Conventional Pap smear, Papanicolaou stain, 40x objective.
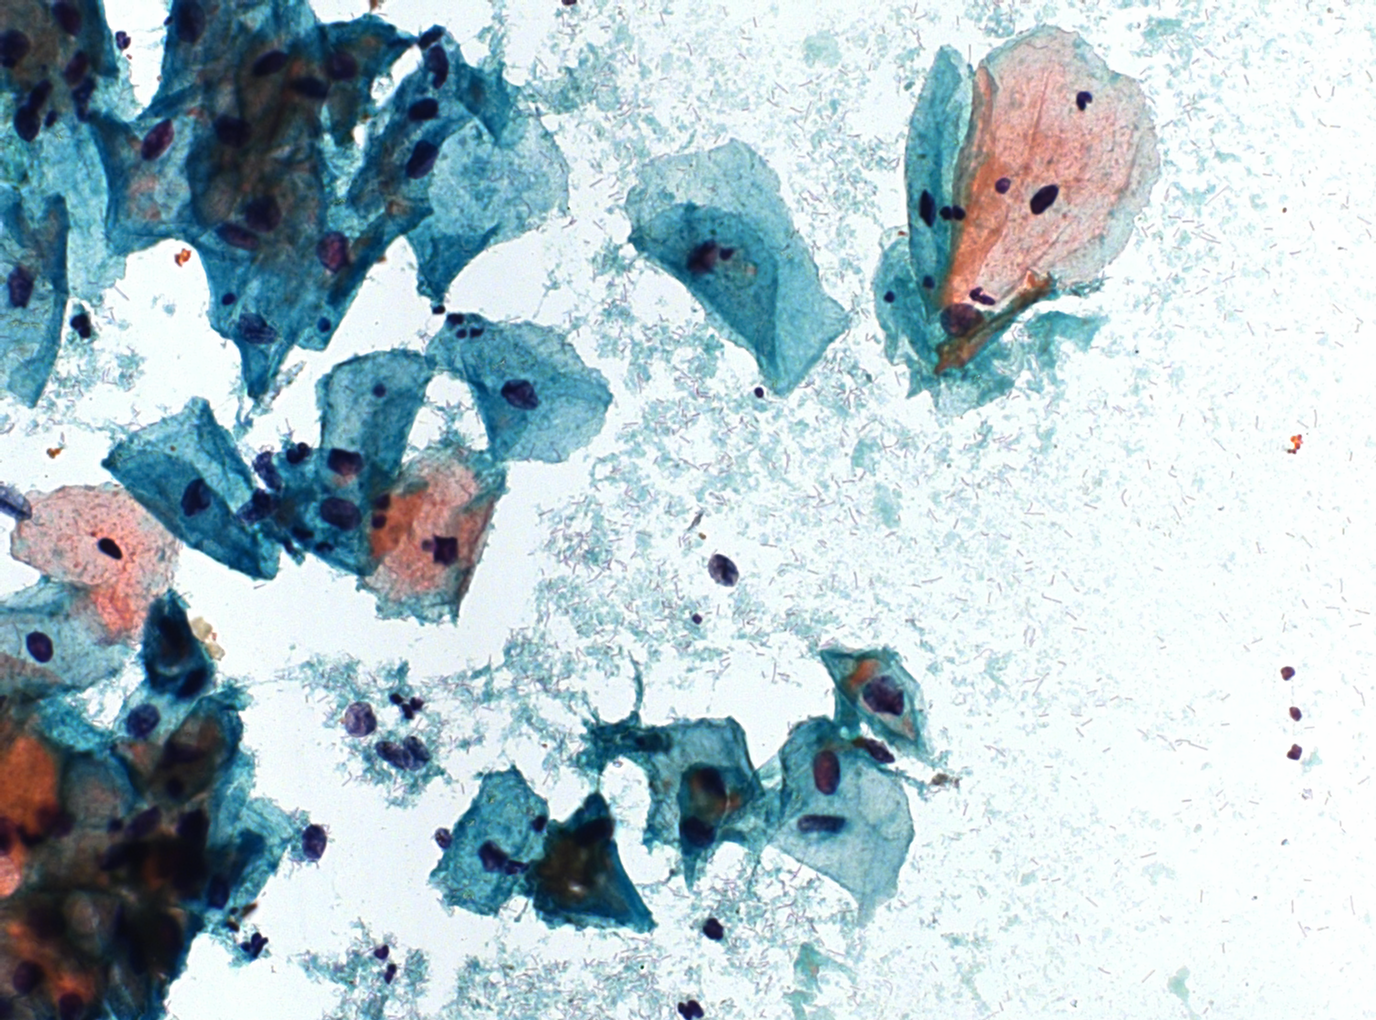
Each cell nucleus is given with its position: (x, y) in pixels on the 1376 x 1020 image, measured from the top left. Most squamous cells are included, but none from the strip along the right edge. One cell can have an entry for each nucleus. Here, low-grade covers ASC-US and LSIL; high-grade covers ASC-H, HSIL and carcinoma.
- (270, 62): NILM
- (349, 62): NILM
- (310, 88): NILM
- (432, 105): NILM
- (237, 133): NILM
- (157, 143): NILM
- (424, 164): NILM
- (1039, 197): NILM
- (932, 213): NILM
- (264, 215): NILM
- (243, 239): NILM
- (334, 258): NILM
- (709, 259): NILM
- (19, 286): NILM
- (955, 325): NILM
- (259, 328): NILM
- (523, 391): NILM
- (348, 459): NILM
- (273, 477): NILM
- (197, 495): NILM
- (338, 520): NILM
- (113, 547): NILM
- (450, 551): NILM
- (48, 645): NILM
- (890, 697): NILM
- (150, 714): NILM
- (828, 774): NILM
- (712, 779): NILM
- (142, 818): NILM
- (827, 822): NILM
- (699, 830): NILM
- (494, 852): NILM
- (214, 895): NILM
- (24, 974): NILM
Highest grade among these cells: negative (NILM).